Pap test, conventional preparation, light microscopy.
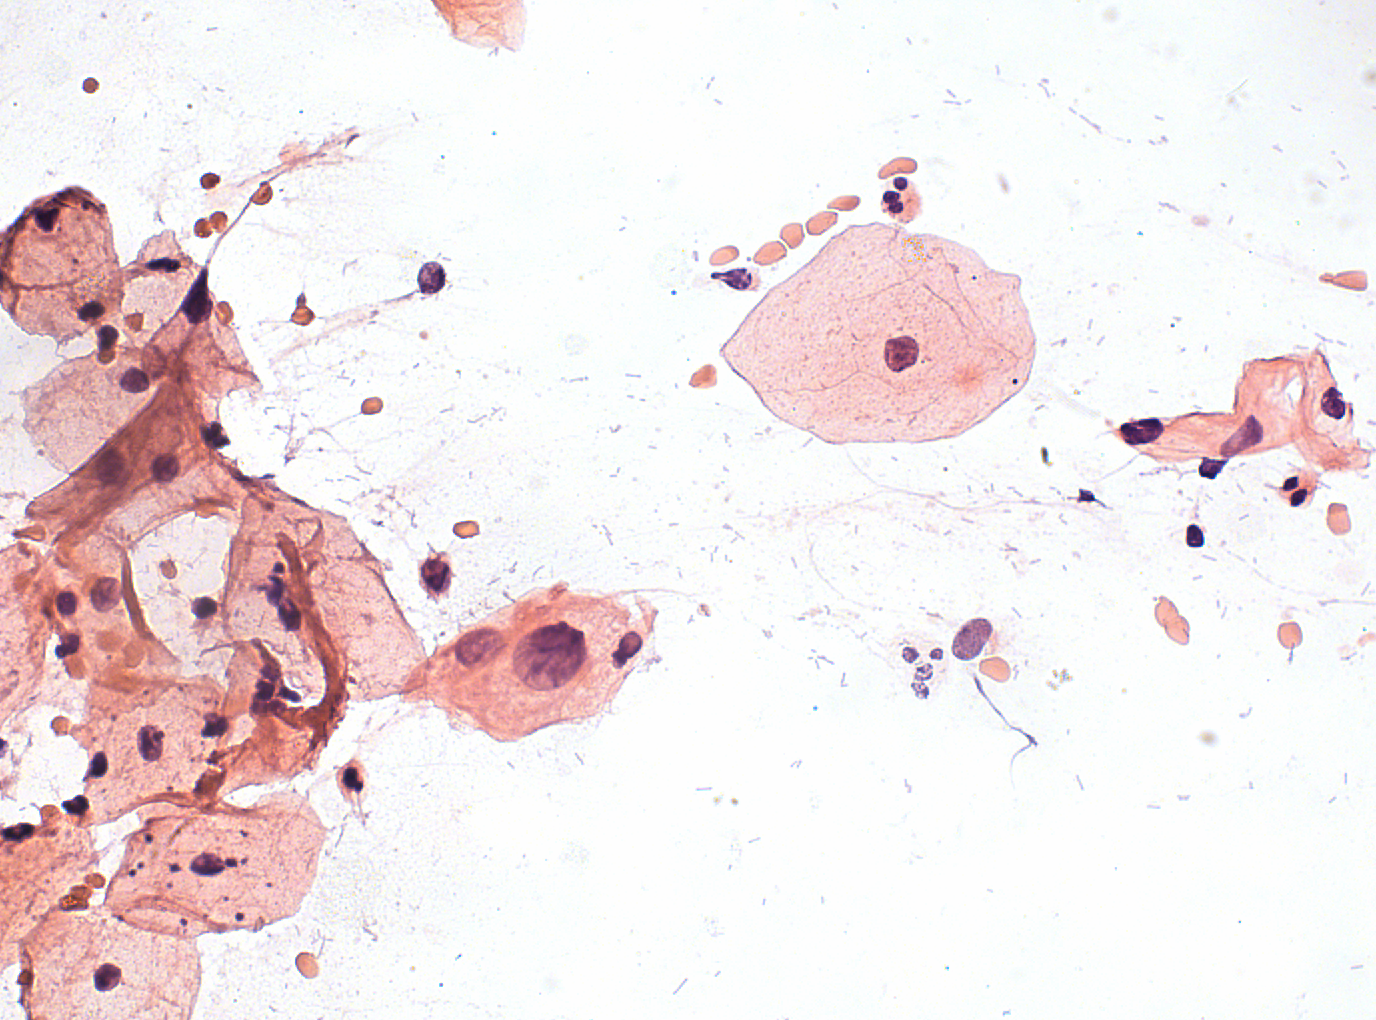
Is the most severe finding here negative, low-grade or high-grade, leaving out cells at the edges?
Low-grade (ASC-US or LSIL).
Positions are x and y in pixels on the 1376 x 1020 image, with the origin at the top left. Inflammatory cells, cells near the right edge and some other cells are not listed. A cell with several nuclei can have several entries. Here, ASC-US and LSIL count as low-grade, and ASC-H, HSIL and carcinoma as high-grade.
1. NILM: x=47, y=212
2. NILM: x=890, y=356
3. NILM: x=137, y=381
4. NILM: x=1145, y=427
5. Low-grade: x=1245, y=440
6. NILM: x=114, y=464
7. NILM: x=165, y=465
8. NILM: x=270, y=587
9. NILM: x=101, y=599
10. NILM: x=285, y=611
11. Low-grade: x=483, y=646
12. Low-grade: x=546, y=661
13. NILM: x=152, y=746
14. NILM: x=201, y=860
15. NILM: x=107, y=973
Listed nuclei by grade: 12 NILM and 3 low-grade.